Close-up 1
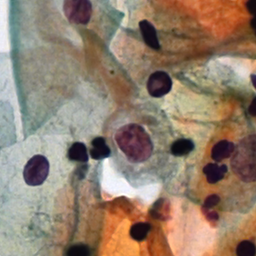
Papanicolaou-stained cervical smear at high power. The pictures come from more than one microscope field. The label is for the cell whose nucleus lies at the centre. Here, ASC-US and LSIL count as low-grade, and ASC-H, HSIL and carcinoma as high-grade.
Read as negative (NILM).
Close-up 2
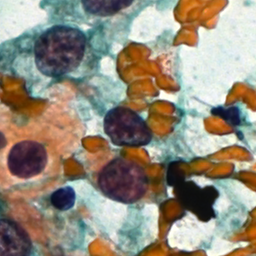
Read as high-grade range, ASC-H to squamous cell carcinoma.
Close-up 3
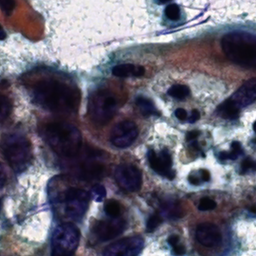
High-grade range, ASC-H to squamous cell carcinoma.
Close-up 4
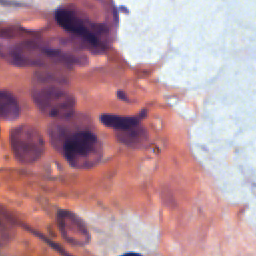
Seen here: negative (NILM).
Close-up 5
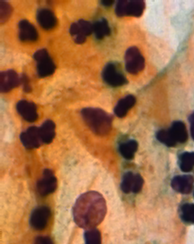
Read as negative (NILM).
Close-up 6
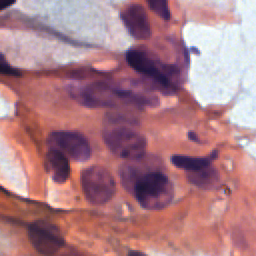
Read as negative (NILM).